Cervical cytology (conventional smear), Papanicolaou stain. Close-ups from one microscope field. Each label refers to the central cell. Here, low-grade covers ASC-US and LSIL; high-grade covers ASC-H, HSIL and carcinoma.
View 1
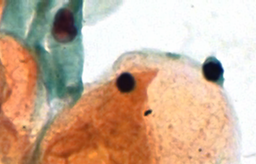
Interpretation: negative for intraepithelial lesion or malignancy (NILM).
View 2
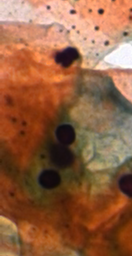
Classified as negative for intraepithelial lesion or malignancy (NILM).
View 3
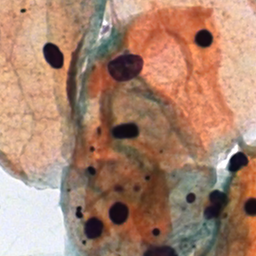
Interpretation: negative for intraepithelial lesion or malignancy (NILM).
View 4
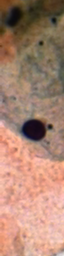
Read as negative for intraepithelial lesion or malignancy (NILM).
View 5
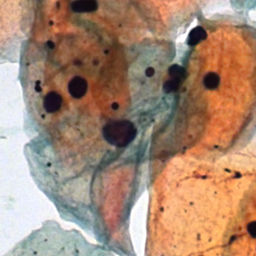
Read as negative for intraepithelial lesion or malignancy (NILM).
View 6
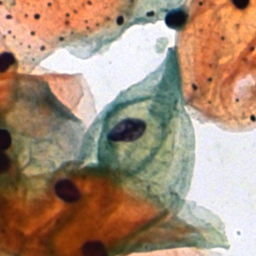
Seen here: negative for intraepithelial lesion or malignancy (NILM).